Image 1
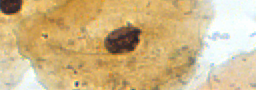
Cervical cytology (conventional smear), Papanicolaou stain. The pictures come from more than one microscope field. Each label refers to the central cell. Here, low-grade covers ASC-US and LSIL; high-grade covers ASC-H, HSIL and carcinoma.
Grade: NILM
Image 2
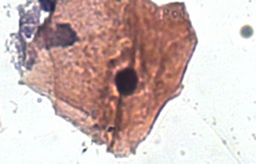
Grade: NILM
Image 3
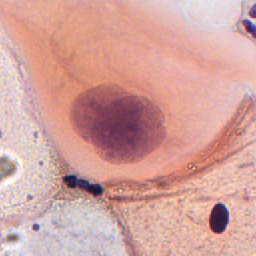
Grade: low-grade range, ASC-US to LSIL
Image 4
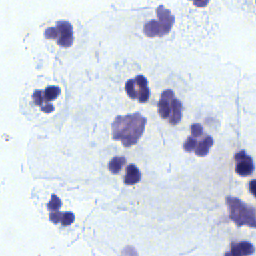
Grade: NILM